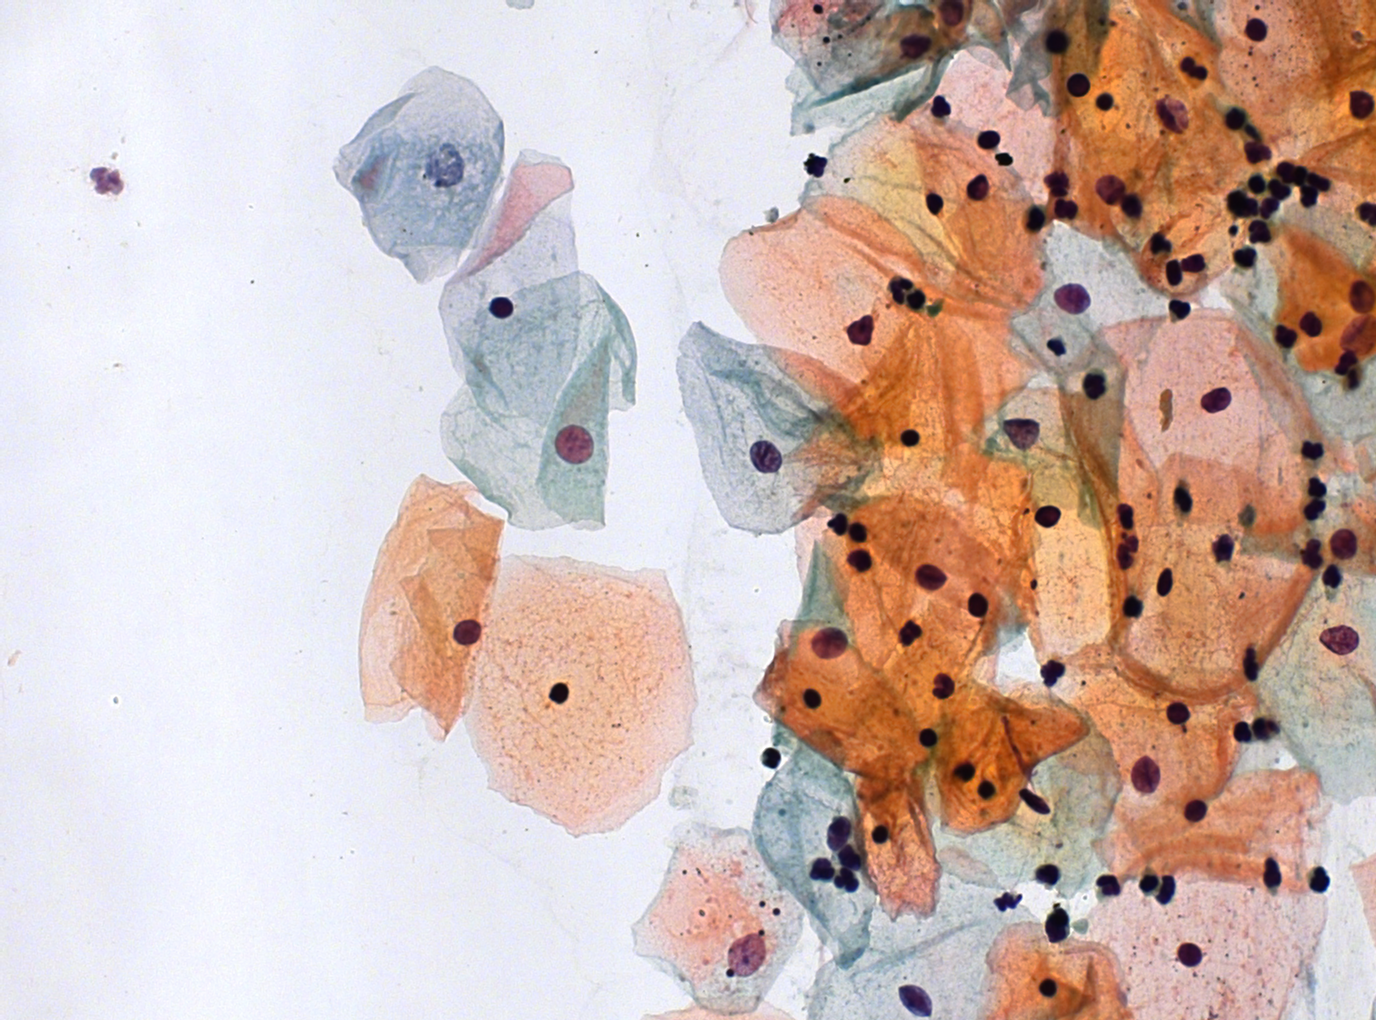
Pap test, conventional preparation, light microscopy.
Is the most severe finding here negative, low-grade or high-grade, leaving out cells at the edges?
Negative (NILM).
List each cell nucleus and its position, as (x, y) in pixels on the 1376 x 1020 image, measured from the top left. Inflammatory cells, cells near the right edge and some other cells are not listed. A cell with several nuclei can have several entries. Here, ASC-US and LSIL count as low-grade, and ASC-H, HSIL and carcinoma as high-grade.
- (957, 9): NILM
- (1259, 26): NILM
- (914, 44): NILM
- (1078, 80): NILM
- (1105, 101): NILM
- (1177, 109): NILM
- (989, 138): NILM
- (1116, 186): NILM
- (933, 200): NILM
- (1176, 270): NILM
- (1076, 297): NILM
- (501, 305): NILM
- (860, 328): NILM
- (1220, 400): NILM
- (1022, 435): NILM
- (582, 442): NILM
- (765, 452): NILM
- (1046, 517): NILM
- (930, 572): NILM
- (1166, 580): NILM
- (982, 604): NILM
- (470, 628): NILM
- (832, 640): NILM
- (561, 691): NILM
- (814, 698): NILM
- (1180, 711): NILM
- (926, 734): NILM
- (1148, 773): NILM
- (987, 787): NILM
- (1035, 801): NILM
- (1194, 809): NILM
- (879, 828): NILM
- (840, 834): NILM
- (1193, 952): NILM
- (750, 956): NILM
- (1050, 983): NILM
- (918, 1000): NILM
Listed nuclei by grade: 37 NILM.